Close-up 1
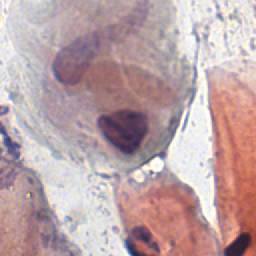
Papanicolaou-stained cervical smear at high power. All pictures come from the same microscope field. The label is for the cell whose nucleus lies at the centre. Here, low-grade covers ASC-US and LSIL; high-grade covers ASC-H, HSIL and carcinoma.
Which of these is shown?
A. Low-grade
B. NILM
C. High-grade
A. Low-grade
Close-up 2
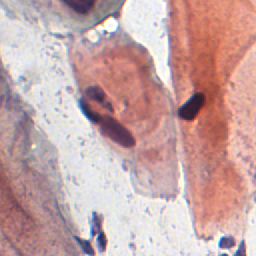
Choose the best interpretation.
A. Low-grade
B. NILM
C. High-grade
B. NILM